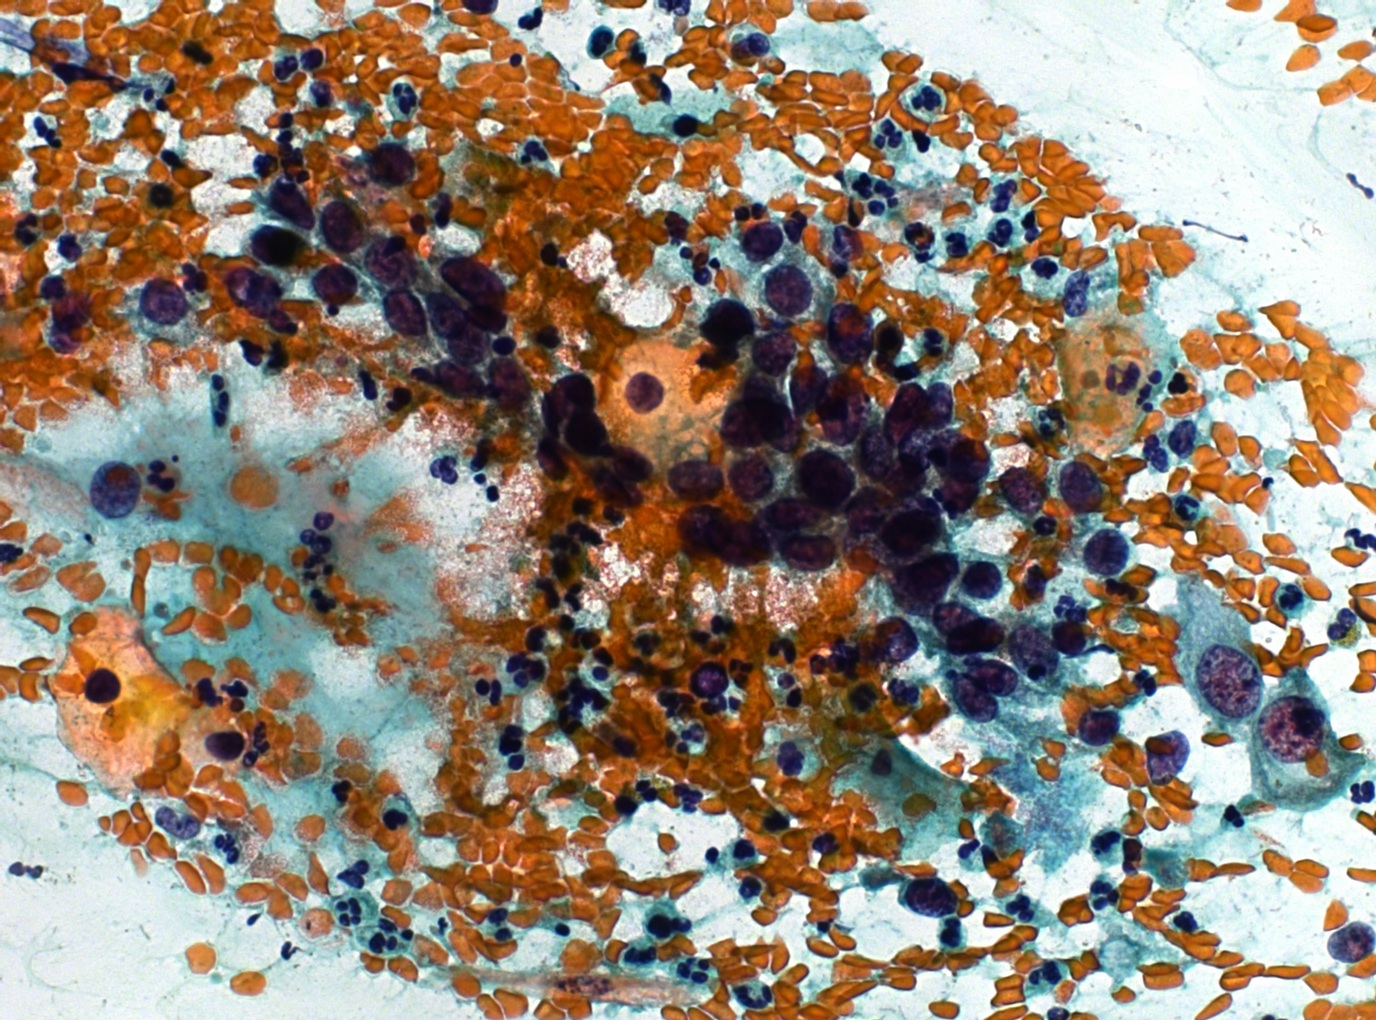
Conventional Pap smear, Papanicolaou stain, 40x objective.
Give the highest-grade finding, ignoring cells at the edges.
High-grade range, ASC-H to squamous cell carcinoma.
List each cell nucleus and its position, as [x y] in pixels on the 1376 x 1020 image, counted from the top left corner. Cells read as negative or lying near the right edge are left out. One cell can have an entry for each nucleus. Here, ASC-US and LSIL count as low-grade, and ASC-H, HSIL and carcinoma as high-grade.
High-grade at [383 156]
High-grade at [290 203]
High-grade at [342 219]
High-grade at [758 231]
High-grade at [279 245]
High-grade at [398 260]
High-grade at [333 275]
High-grade at [480 281]
High-grade at [248 288]
High-grade at [783 290]
High-grade at [155 297]
High-grade at [402 308]
High-grade at [68 312]
High-grade at [444 317]
High-grade at [735 320]
High-grade at [468 339]
High-grade at [506 378]
High-grade at [452 383]
High-grade at [813 391]
High-grade at [906 404]
High-grade at [939 404]
High-grade at [825 412]
High-grade at [789 421]
High-grade at [585 422]
High-grade at [879 449]
High-grade at [957 458]
High-grade at [549 459]
High-grade at [746 461]
High-grade at [635 467]
High-grade at [822 470]
High-grade at [912 473]
High-grade at [698 478]
High-grade at [117 479]
High-grade at [1083 481]
High-grade at [1026 485]
High-grade at [614 492]
High-grade at [864 514]
High-grade at [791 517]
High-grade at [710 526]
High-grade at [912 536]
High-grade at [755 544]
High-grade at [821 548]
High-grade at [1098 551]
High-grade at [936 575]
High-grade at [983 583]
High-grade at [954 620]
High-grade at [903 639]
High-grade at [1028 659]
High-grade at [981 675]
High-grade at [1229 677]
High-grade at [978 702]
High-grade at [1101 726]
High-grade at [1163 758]
High-grade at [936 900]